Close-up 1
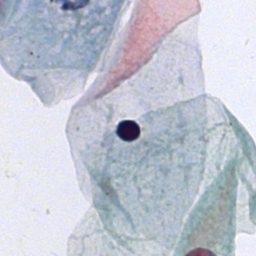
Cervical cytology (conventional smear), Papanicolaou stain.
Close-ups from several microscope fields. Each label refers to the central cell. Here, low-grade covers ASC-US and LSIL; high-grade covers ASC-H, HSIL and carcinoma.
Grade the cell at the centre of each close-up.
Negative for intraepithelial lesion or malignancy (NILM).
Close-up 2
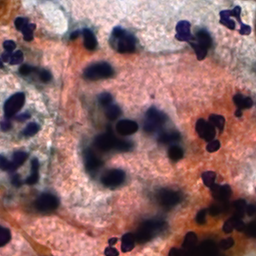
Interpretation: negative for intraepithelial lesion or malignancy (NILM).
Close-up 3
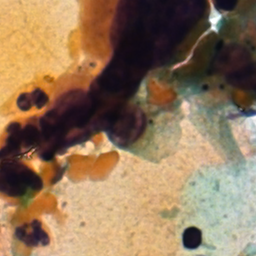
Classified as high-grade range, ASC-H to squamous cell carcinoma.
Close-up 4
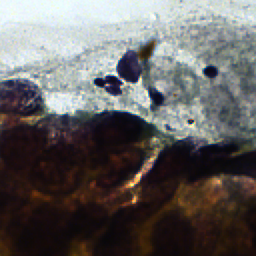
Read as high-grade range, ASC-H to squamous cell carcinoma.
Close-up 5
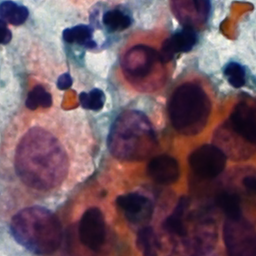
Seen here: high-grade range, ASC-H to squamous cell carcinoma.